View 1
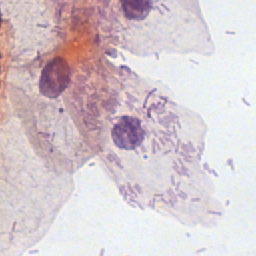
Conventional Pap smear, Papanicolaou stain, 40x objective.
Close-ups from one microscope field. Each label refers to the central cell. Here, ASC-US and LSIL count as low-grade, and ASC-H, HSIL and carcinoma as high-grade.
Classified as negative (NILM).
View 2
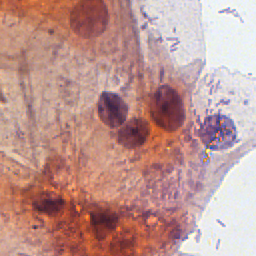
Negative (NILM).
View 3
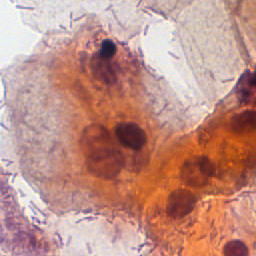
Classified as negative (NILM).